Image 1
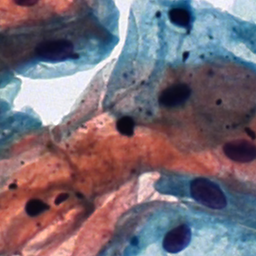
Papanicolaou-stained cervical smear at high power.
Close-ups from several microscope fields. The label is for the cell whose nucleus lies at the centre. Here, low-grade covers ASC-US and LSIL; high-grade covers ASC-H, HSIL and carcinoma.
Read as negative for intraepithelial lesion or malignancy (NILM).
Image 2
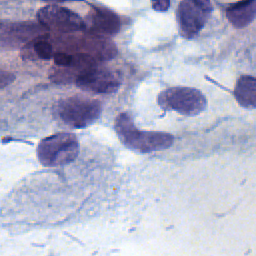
Negative for intraepithelial lesion or malignancy (NILM).
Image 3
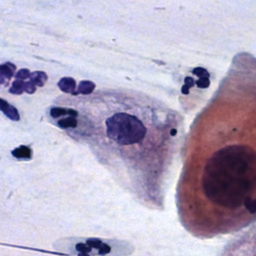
Seen here: low-grade (ASC-US or LSIL).
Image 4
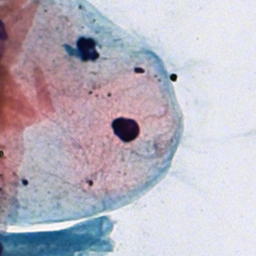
Seen here: negative for intraepithelial lesion or malignancy (NILM).